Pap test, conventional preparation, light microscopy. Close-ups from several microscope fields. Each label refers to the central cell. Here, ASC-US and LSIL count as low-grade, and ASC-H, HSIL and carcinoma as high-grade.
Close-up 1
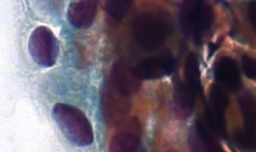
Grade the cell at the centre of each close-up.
Interpretation: high-grade.
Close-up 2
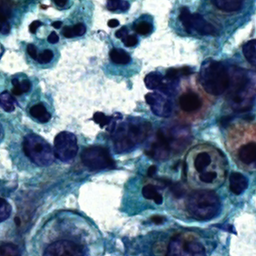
Seen here: high-grade.
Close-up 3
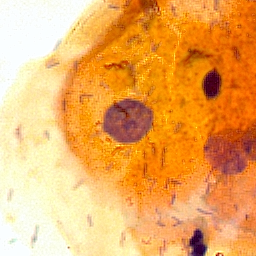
Read as NILM.
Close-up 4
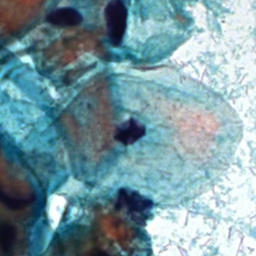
NILM.
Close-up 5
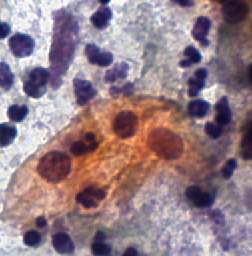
Seen here: NILM.
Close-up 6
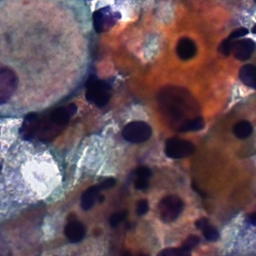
NILM.
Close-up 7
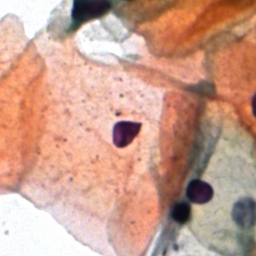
Read as NILM.
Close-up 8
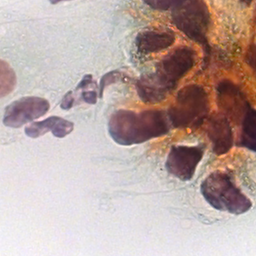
High-grade.